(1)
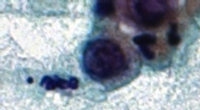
Papanicolaou-stained cervical smear at high power.
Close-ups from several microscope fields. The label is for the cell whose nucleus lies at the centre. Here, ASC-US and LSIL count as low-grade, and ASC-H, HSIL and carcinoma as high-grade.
Grade: high-grade range, ASC-H to squamous cell carcinoma
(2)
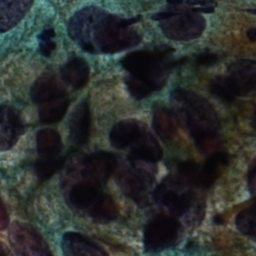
Grade: high-grade range, ASC-H to squamous cell carcinoma
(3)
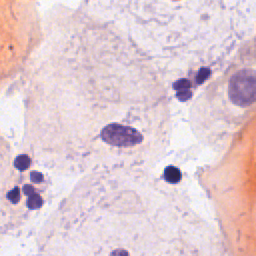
Grade: NILM